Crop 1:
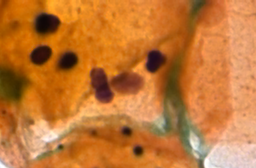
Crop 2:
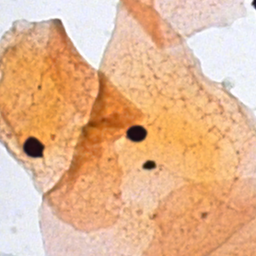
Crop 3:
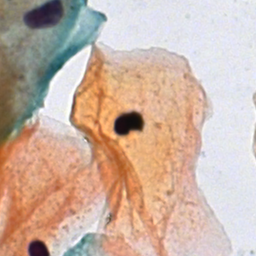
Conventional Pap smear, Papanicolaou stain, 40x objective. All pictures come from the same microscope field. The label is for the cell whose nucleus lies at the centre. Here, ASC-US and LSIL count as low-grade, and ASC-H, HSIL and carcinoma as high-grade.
Crop 1: negative for intraepithelial lesion or malignancy (NILM)
Crop 2: negative for intraepithelial lesion or malignancy (NILM)
Crop 3: negative for intraepithelial lesion or malignancy (NILM)